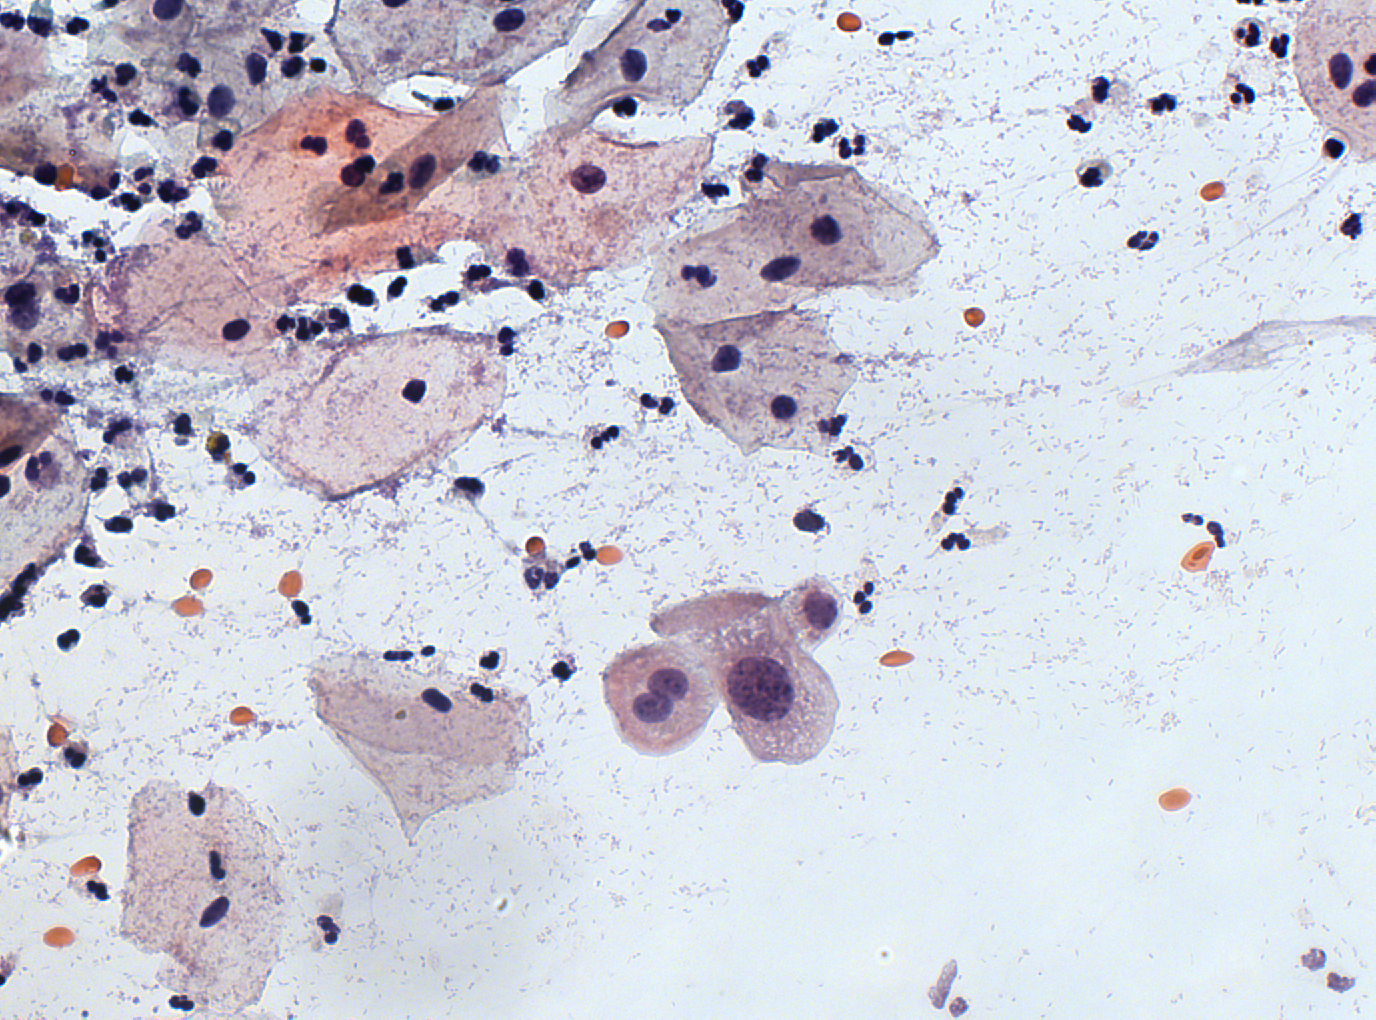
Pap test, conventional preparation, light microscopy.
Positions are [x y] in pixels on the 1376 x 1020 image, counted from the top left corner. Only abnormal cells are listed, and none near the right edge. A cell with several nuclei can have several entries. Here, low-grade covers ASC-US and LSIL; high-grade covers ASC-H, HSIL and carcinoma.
1. Low-grade (ASC-US or LSIL): [762 688]
Highest grade among these cells: low-grade (ASC-US or LSIL).